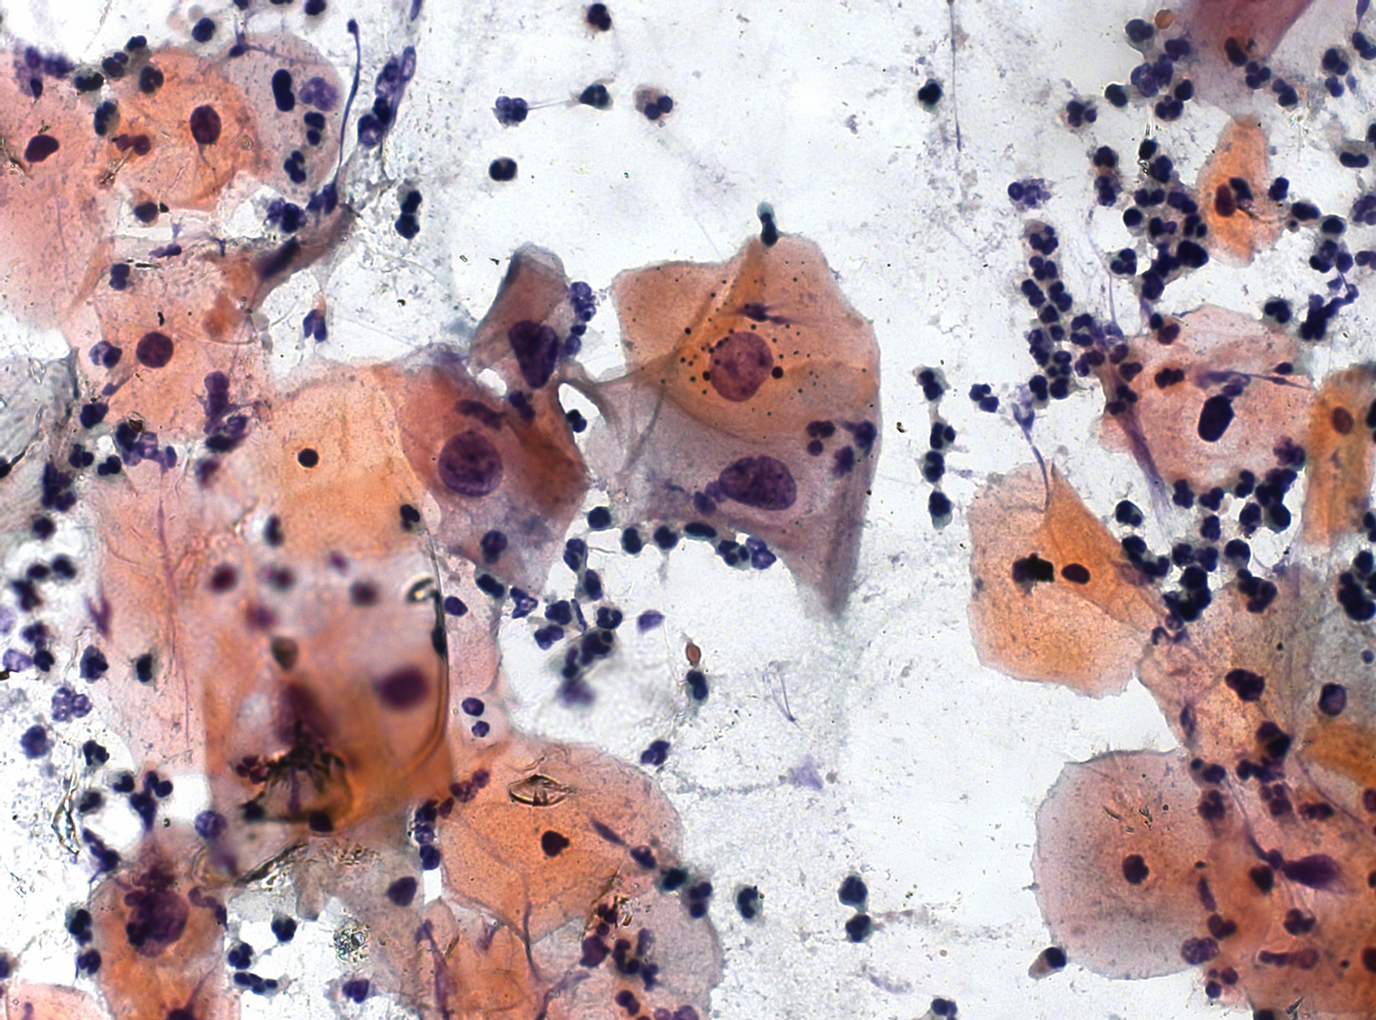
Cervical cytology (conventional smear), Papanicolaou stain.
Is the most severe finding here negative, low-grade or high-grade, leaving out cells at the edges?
Low-grade range, ASC-US to LSIL.
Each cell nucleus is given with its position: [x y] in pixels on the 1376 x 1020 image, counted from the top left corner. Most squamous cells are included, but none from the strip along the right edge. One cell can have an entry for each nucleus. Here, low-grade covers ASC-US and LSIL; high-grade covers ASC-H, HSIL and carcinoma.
Atypical or low-grade squamous change (ASC-US or LSIL): [280 88]; [205 127]; [40 148]; [155 346]; [537 351]; [739 367]; [1215 418]; [470 465]; [758 482]; [154 922]
Negative for intraepithelial lesion or malignancy (NILM): [1233 48]; [1224 196]; [312 453]; [1079 576]; [1244 681]; [549 841]; [1135 863]; [403 890]; [597 948]
Listed nuclei by grade: 10 low-grade and 9 NILM.